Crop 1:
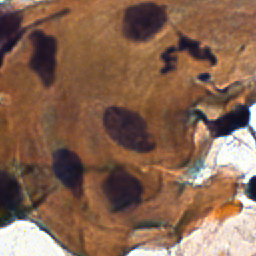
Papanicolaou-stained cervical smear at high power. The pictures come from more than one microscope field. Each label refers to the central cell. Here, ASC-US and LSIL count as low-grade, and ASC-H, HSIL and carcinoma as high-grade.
Grade: low-grade range, ASC-US to LSIL
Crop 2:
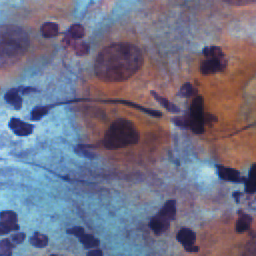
Grade: negative for intraepithelial lesion or malignancy (NILM)
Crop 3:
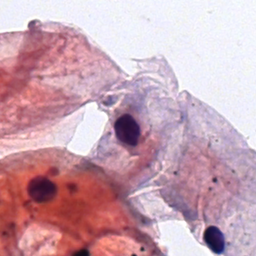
Grade: negative for intraepithelial lesion or malignancy (NILM)